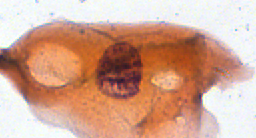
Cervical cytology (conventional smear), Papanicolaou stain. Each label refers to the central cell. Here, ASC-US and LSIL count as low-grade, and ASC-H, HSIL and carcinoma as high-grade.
Grade: low-grade